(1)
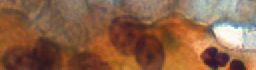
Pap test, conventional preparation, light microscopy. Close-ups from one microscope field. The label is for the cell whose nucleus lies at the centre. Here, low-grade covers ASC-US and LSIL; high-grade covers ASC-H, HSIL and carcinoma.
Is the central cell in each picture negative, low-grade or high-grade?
Negative for intraepithelial lesion or malignancy (NILM).
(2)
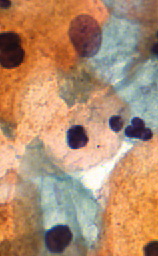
Negative for intraepithelial lesion or malignancy (NILM).
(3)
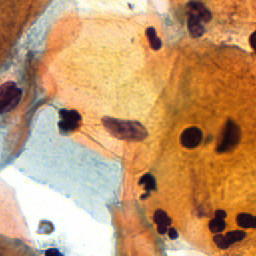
Negative for intraepithelial lesion or malignancy (NILM).